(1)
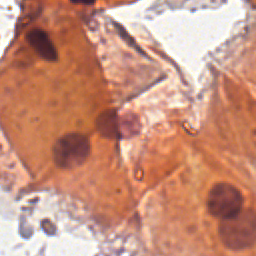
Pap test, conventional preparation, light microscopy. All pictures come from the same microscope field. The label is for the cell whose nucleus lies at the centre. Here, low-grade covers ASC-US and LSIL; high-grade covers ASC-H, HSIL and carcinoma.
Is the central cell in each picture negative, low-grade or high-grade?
Classified as NILM.
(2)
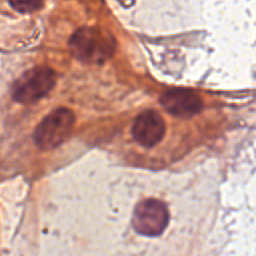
Classified as NILM.